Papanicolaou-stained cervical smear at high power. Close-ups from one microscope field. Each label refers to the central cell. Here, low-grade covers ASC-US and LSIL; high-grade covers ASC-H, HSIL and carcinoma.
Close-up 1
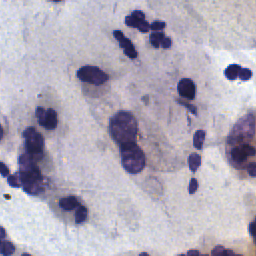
Grade: NILM
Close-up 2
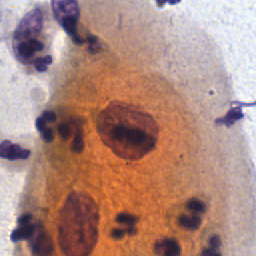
Grade: low-grade
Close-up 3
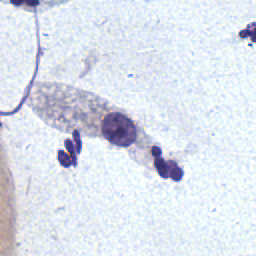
Grade: NILM